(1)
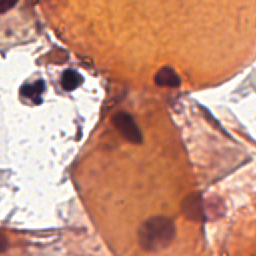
Conventional Pap smear, Papanicolaou stain, 40x objective.
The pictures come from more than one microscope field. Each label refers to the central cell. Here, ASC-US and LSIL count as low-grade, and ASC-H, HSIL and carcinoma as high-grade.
Negative for intraepithelial lesion or malignancy (NILM).
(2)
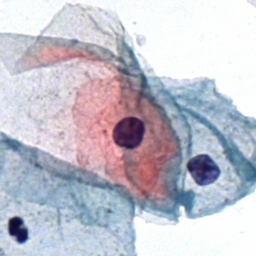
Read as negative for intraepithelial lesion or malignancy (NILM).
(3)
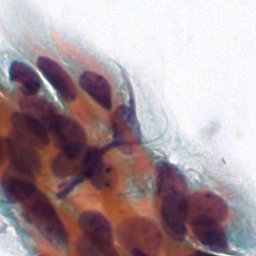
Interpretation: high-grade range, ASC-H to squamous cell carcinoma.
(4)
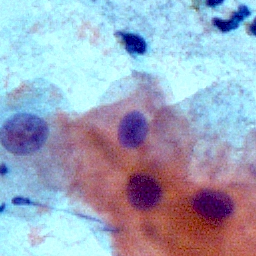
Negative for intraepithelial lesion or malignancy (NILM).